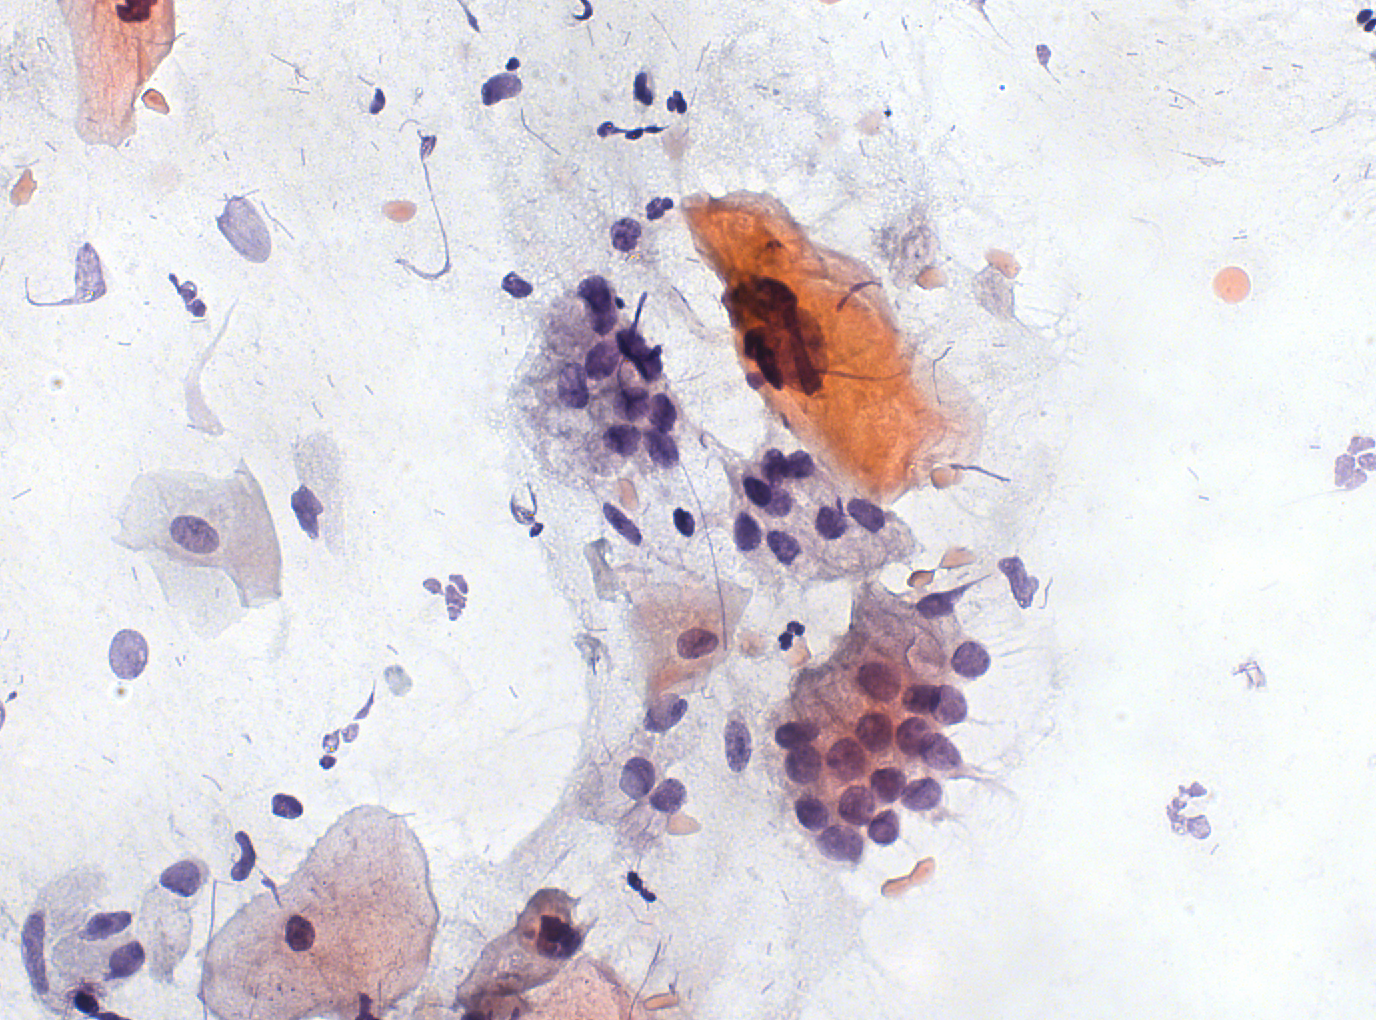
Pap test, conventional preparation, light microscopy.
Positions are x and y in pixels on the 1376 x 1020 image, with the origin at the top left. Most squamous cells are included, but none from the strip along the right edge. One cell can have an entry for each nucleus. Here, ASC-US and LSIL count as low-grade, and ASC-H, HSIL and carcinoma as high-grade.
1. Low-grade: x=769, y=300
2. NILM: x=604, y=305
3. NILM: x=635, y=340
4. Low-grade: x=802, y=350
5. NILM: x=597, y=365
6. NILM: x=652, y=369
7. NILM: x=582, y=386
8. NILM: x=643, y=398
9. NILM: x=660, y=421
10. NILM: x=633, y=433
11. NILM: x=663, y=439
12. NILM: x=777, y=464
13. NILM: x=797, y=464
14. NILM: x=760, y=486
15. NILM: x=772, y=504
16. NILM: x=867, y=516
17. NILM: x=830, y=518
18. NILM: x=755, y=528
19. NILM: x=197, y=539
20. NILM: x=795, y=544
21. NILM: x=699, y=637
22. NILM: x=968, y=655
23. NILM: x=878, y=687
24. NILM: x=675, y=698
25. NILM: x=918, y=702
26. NILM: x=940, y=710
27. NILM: x=785, y=729
28. NILM: x=869, y=732
29. NILM: x=910, y=735
30. NILM: x=927, y=742
31. NILM: x=844, y=758
32. NILM: x=802, y=763
33. NILM: x=645, y=770
34. NILM: x=885, y=784
35. NILM: x=669, y=787
36. NILM: x=923, y=788
37. NILM: x=857, y=803
38. NILM: x=819, y=817
39. NILM: x=879, y=830
40. NILM: x=840, y=844
41. NILM: x=179, y=875
42. NILM: x=94, y=920
43. NILM: x=302, y=937
44. NILM: x=557, y=939
45. NILM: x=117, y=956
Most severe finding listed: low-grade (ASC-US or LSIL).